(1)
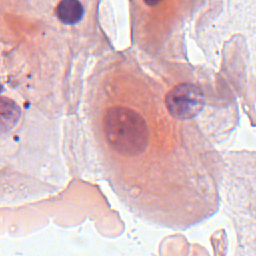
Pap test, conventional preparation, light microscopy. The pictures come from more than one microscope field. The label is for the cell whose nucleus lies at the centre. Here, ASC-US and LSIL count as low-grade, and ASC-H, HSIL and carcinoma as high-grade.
Atypical or low-grade squamous change (ASC-US or LSIL).
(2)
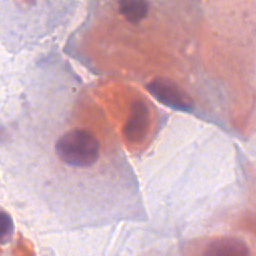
NILM.
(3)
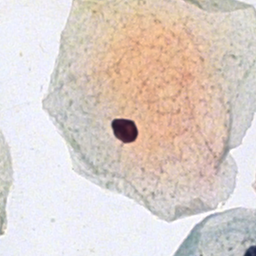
Read as NILM.
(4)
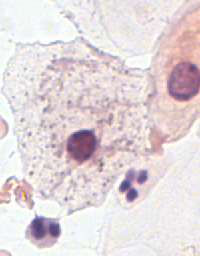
NILM.
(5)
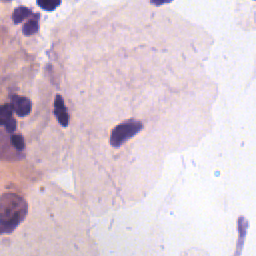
Read as NILM.
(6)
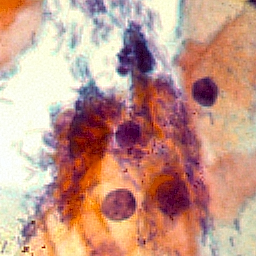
Seen here: NILM.
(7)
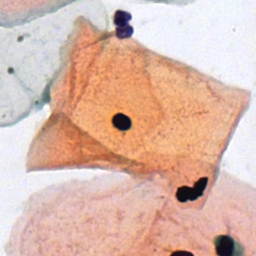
NILM.
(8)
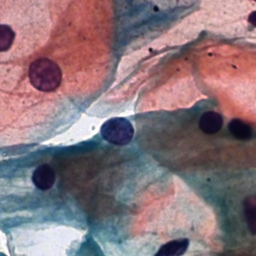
NILM.